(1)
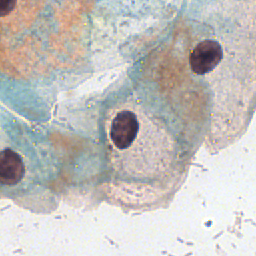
Pap test, conventional preparation, light microscopy.
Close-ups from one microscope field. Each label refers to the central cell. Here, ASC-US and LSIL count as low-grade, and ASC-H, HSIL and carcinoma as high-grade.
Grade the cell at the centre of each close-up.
Negative (NILM).
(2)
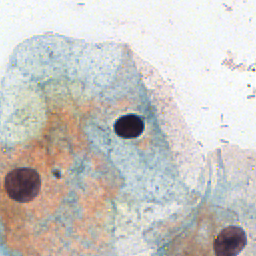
Negative (NILM).